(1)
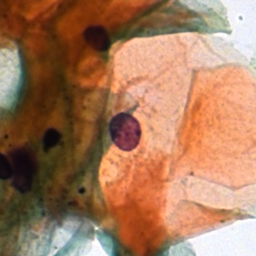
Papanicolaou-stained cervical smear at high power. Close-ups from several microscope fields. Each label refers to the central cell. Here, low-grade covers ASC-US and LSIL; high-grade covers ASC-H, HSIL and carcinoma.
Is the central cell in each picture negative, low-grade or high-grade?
Interpretation: negative (NILM).
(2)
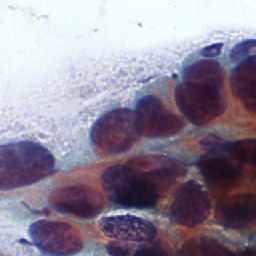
Classified as high-grade range, ASC-H to squamous cell carcinoma.
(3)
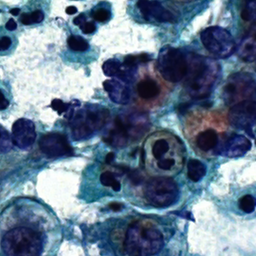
High-grade range, ASC-H to squamous cell carcinoma.
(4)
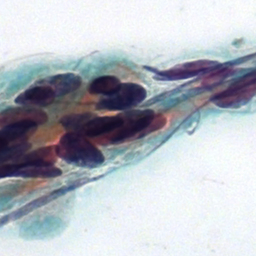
Interpretation: high-grade range, ASC-H to squamous cell carcinoma.